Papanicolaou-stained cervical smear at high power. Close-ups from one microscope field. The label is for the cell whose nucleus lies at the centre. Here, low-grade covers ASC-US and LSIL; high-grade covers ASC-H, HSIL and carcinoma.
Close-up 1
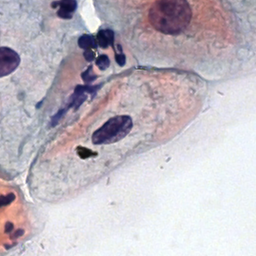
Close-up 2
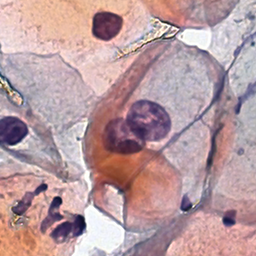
{"close-up_1": "NILM", "close-up_2": "low-grade"}